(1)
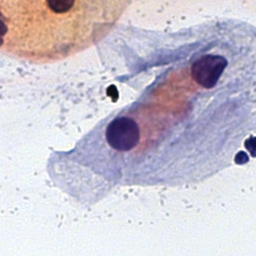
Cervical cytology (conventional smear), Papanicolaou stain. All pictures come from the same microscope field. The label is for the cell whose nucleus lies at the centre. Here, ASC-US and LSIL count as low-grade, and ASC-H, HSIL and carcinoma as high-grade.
{"grade": "NILM"}
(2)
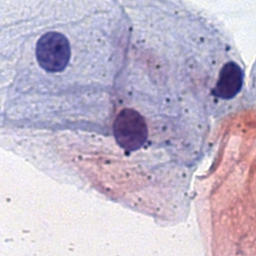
{"grade": "NILM"}
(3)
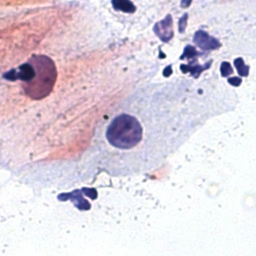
{"grade": "NILM"}
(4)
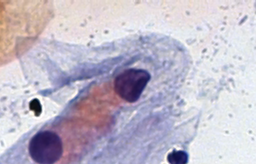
{"grade": "NILM"}
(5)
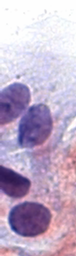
{"grade": "NILM"}
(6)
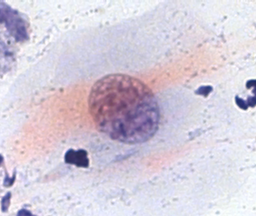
{"grade": "low-grade"}
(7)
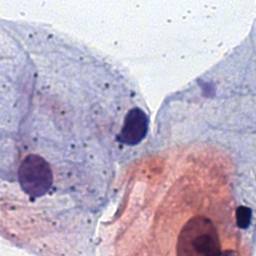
{"grade": "NILM"}
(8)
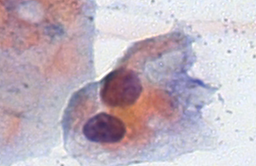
{"grade": "NILM"}